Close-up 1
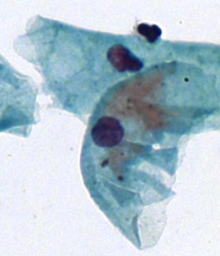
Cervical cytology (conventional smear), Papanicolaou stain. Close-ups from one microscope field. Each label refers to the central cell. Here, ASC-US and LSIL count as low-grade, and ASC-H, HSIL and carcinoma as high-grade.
{"grade": "NILM"}
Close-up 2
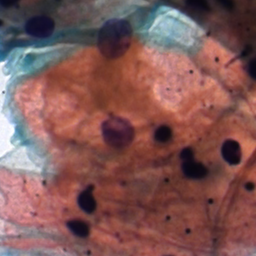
{"grade": "NILM"}
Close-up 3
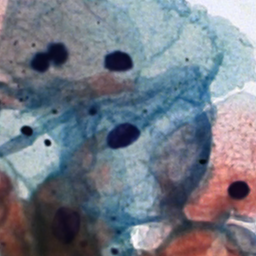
{"grade": "NILM"}
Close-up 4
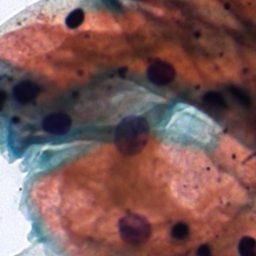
{"grade": "NILM"}